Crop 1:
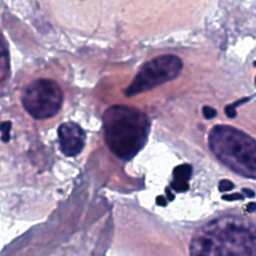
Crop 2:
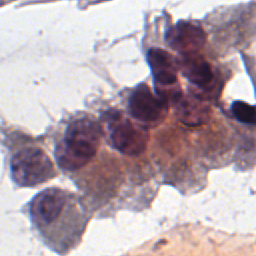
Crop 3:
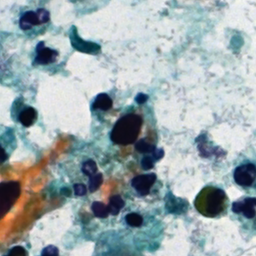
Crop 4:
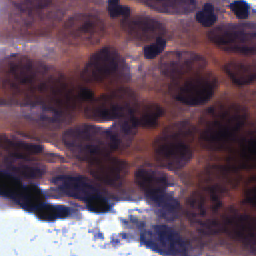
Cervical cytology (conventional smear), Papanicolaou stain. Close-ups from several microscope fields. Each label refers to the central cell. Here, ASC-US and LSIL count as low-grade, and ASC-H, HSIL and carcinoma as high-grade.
Crop 1: low-grade range, ASC-US to LSIL
Crop 2: negative for intraepithelial lesion or malignancy (NILM)
Crop 3: low-grade range, ASC-US to LSIL
Crop 4: high-grade range, ASC-H to squamous cell carcinoma